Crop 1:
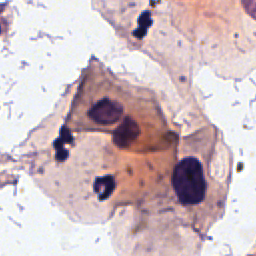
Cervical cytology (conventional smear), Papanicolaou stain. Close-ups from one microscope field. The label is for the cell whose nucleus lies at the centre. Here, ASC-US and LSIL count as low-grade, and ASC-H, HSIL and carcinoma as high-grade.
Grade: NILM
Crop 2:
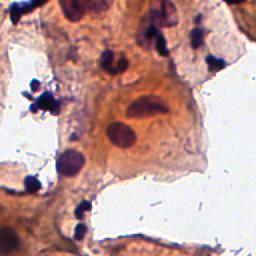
Grade: NILM
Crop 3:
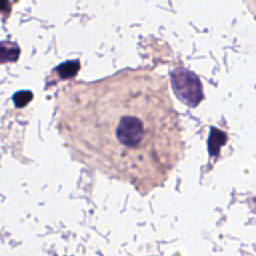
Grade: NILM
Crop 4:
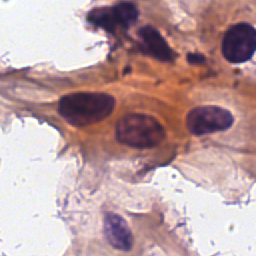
Grade: low-grade (ASC-US or LSIL)
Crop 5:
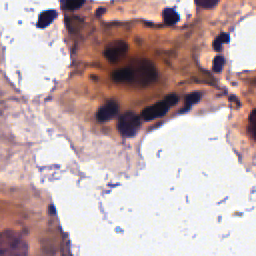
Grade: NILM
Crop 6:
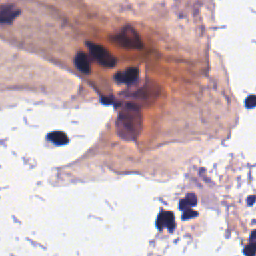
Grade: NILM
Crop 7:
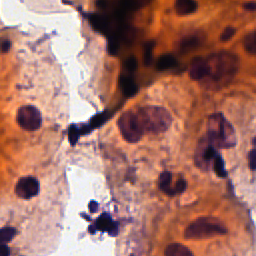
Grade: NILM
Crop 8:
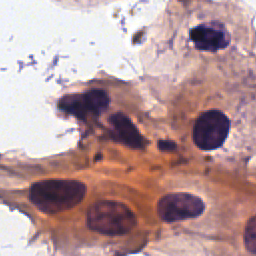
Grade: low-grade (ASC-US or LSIL)